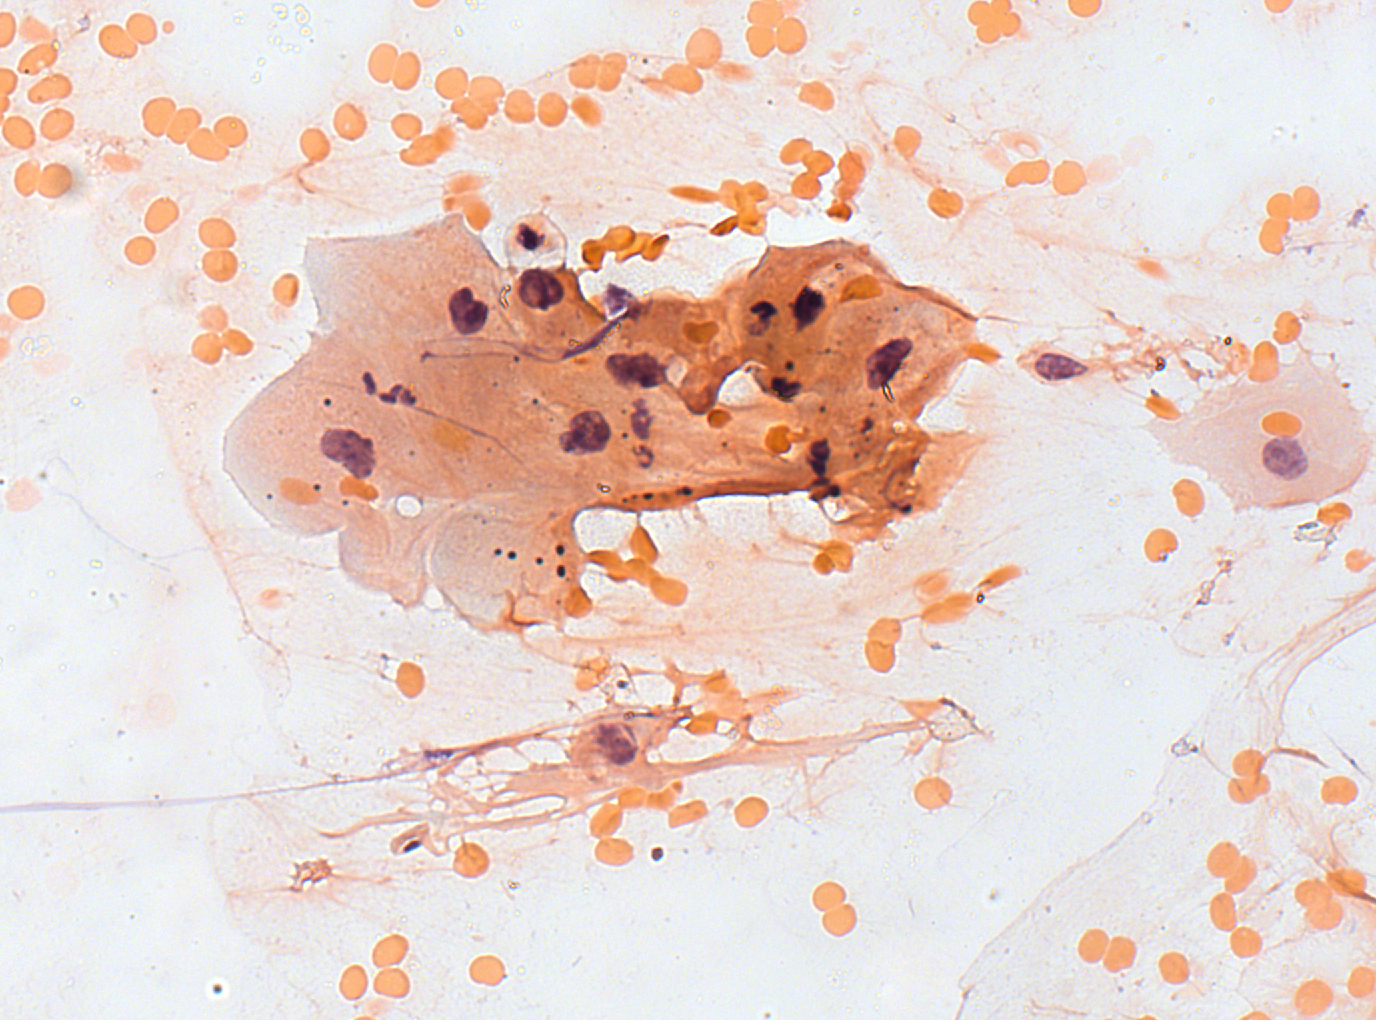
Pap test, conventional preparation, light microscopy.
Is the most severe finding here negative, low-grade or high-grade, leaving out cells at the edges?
Low-grade range, ASC-US to LSIL.
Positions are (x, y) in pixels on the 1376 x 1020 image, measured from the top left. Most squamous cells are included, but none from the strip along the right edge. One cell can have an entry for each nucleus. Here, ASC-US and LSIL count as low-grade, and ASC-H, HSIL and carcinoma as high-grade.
- (533, 286): low-grade
- (555, 293): low-grade
- (809, 308): low-grade
- (460, 313): low-grade
- (895, 351): low-grade
- (622, 366): low-grade
- (649, 370): low-grade
- (588, 424): low-grade
- (347, 444): low-grade
- (365, 467): low-grade
- (610, 739): low-grade
Listed nuclei by grade: 11 low-grade.